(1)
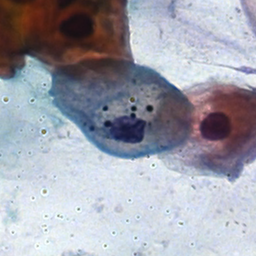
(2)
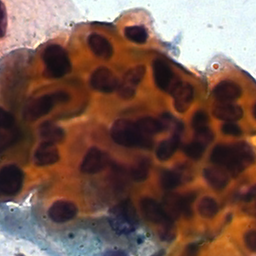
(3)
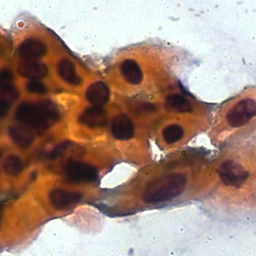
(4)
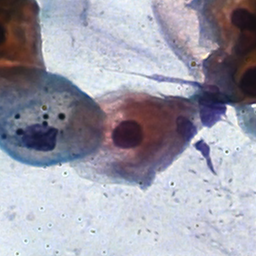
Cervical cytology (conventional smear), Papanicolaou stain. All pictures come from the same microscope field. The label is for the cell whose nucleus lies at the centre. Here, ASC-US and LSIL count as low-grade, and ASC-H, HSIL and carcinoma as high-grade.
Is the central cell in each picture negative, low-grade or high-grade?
Image 1: atypical or low-grade squamous change (ASC-US or LSIL)
Image 2: atypical or low-grade squamous change (ASC-US or LSIL)
Image 3: atypical or low-grade squamous change (ASC-US or LSIL)
Image 4: atypical or low-grade squamous change (ASC-US or LSIL)